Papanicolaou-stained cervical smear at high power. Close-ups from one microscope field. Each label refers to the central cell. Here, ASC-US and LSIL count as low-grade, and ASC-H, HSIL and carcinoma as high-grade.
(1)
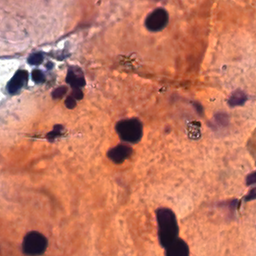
Read as negative for intraepithelial lesion or malignancy (NILM).
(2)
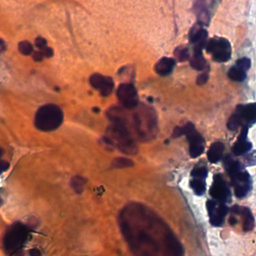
Seen here: low-grade (ASC-US or LSIL).
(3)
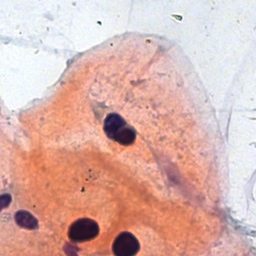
Read as negative for intraepithelial lesion or malignancy (NILM).